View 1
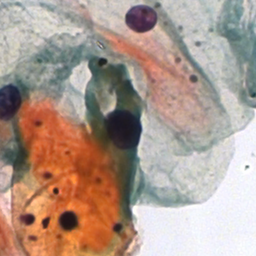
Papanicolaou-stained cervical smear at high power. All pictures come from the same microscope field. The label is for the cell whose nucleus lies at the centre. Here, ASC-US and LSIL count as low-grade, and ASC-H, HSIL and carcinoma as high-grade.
Classified as NILM.
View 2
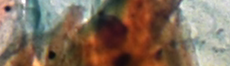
Seen here: NILM.
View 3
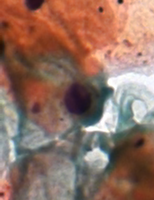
Classified as NILM.